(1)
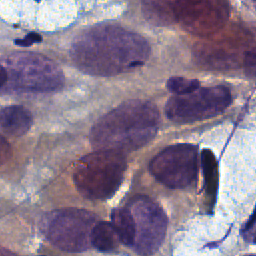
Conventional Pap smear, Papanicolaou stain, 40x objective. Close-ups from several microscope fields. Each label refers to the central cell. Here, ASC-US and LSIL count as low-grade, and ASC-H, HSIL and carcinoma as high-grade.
Seen here: high-grade.
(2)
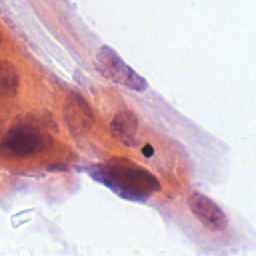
Atypical or low-grade squamous change (ASC-US or LSIL).